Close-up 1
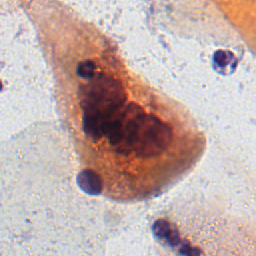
Cervical cytology (conventional smear), Papanicolaou stain.
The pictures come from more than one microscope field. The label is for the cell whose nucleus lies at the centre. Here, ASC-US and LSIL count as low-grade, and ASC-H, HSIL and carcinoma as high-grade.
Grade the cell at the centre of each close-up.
Interpretation: low-grade.
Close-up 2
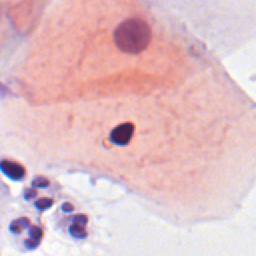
NILM.
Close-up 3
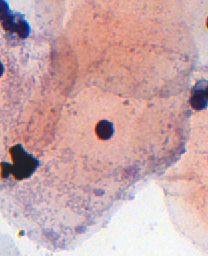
NILM.
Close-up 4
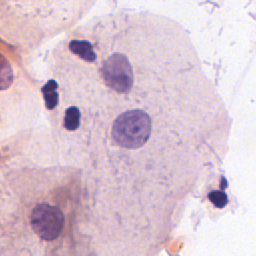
Seen here: NILM.
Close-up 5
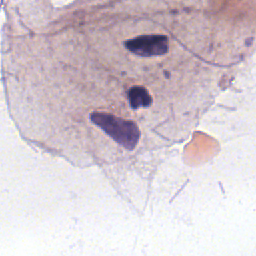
Classified as NILM.
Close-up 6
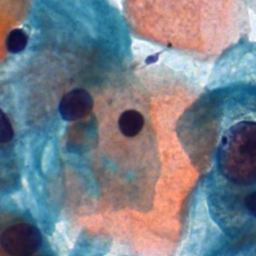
Read as NILM.
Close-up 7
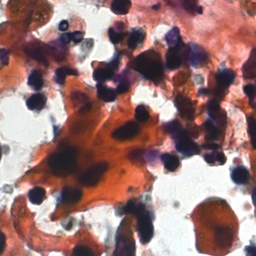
Interpretation: low-grade.
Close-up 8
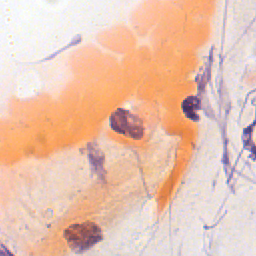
Interpretation: NILM.